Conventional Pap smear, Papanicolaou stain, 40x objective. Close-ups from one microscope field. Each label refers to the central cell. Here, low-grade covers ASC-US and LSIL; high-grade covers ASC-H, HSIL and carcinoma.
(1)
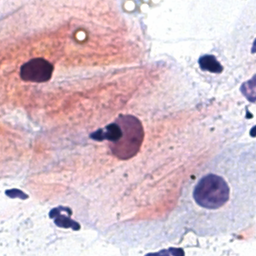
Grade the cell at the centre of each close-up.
Negative (NILM).
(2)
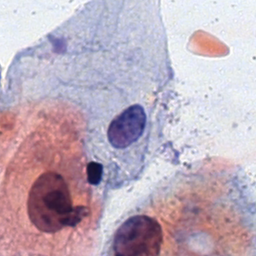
Read as negative (NILM).